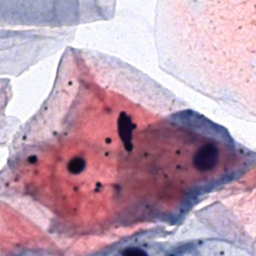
Conventional Pap smear, Papanicolaou stain, 40x objective.
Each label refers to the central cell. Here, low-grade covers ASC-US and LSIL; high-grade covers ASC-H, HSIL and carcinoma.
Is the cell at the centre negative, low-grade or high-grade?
Seen here: NILM.